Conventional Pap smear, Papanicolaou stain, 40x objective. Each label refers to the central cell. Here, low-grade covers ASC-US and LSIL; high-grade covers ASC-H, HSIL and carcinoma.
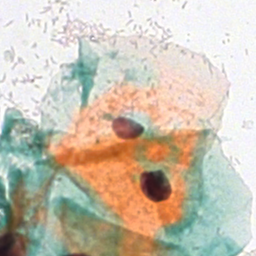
Classified as negative (NILM).